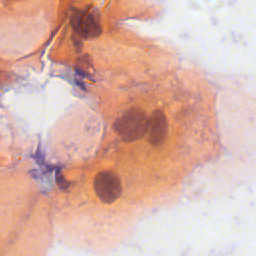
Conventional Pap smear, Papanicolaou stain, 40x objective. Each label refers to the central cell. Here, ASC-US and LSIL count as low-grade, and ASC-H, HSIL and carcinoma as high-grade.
Grade: negative for intraepithelial lesion or malignancy (NILM)